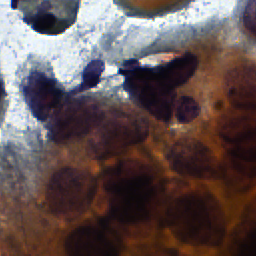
Cervical cytology (conventional smear), Papanicolaou stain.
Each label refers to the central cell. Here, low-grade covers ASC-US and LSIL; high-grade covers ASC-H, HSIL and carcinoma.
Interpretation: high-grade squamous abnormality (ASC-H, HSIL or carcinoma).